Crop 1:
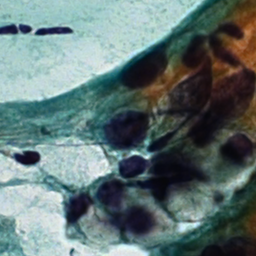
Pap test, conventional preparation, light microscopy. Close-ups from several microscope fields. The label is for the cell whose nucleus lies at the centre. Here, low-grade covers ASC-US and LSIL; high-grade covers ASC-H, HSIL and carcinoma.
Read as high-grade range, ASC-H to squamous cell carcinoma.
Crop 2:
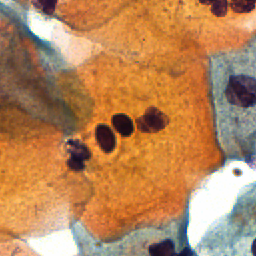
NILM.
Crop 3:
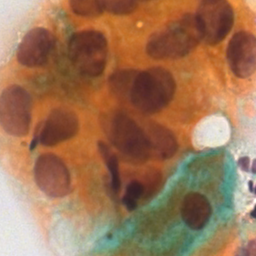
Interpretation: high-grade range, ASC-H to squamous cell carcinoma.